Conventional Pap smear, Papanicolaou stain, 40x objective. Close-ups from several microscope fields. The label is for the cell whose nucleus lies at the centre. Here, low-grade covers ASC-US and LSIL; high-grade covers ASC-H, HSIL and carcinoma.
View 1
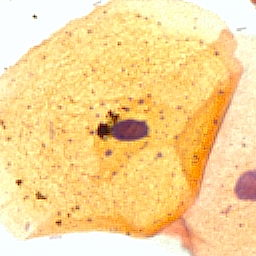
Grade: negative for intraepithelial lesion or malignancy (NILM)
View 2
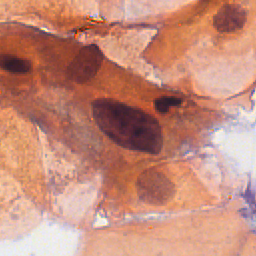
Grade: low-grade
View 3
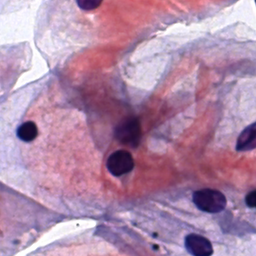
Grade: negative for intraepithelial lesion or malignancy (NILM)